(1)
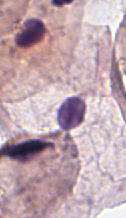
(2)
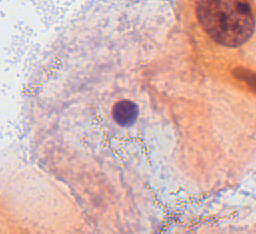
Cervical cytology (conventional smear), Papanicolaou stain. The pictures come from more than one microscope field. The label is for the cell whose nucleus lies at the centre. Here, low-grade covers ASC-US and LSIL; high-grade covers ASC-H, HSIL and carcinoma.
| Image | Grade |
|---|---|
| 1 | negative for intraepithelial lesion or malignancy (NILM) |
| 2 | negative for intraepithelial lesion or malignancy (NILM) |